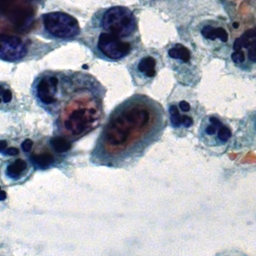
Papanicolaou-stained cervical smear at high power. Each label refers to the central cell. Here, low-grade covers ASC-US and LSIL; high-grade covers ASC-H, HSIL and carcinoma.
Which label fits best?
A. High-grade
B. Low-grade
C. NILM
A. High-grade